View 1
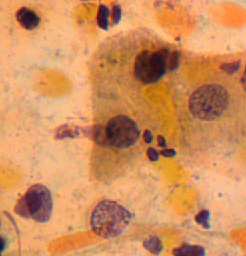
Conventional Pap smear, Papanicolaou stain, 40x objective.
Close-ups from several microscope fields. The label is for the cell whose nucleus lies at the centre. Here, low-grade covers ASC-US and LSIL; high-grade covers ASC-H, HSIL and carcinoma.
{"grade": "NILM"}
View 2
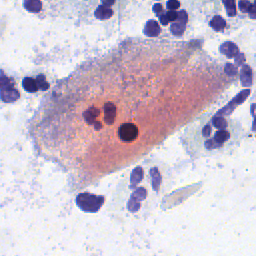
{"grade": "NILM"}
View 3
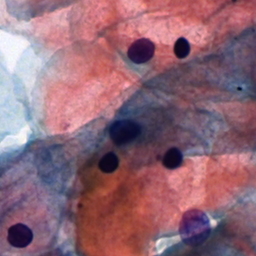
{"grade": "NILM"}
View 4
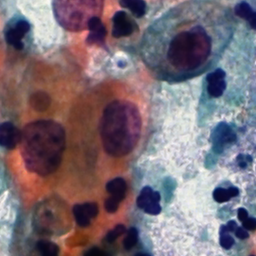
{"grade": "high-grade"}